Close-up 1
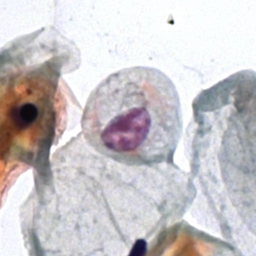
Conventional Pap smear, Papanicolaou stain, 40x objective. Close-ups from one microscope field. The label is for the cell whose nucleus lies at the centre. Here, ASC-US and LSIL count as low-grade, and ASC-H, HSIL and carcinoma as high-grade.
Interpretation: low-grade.
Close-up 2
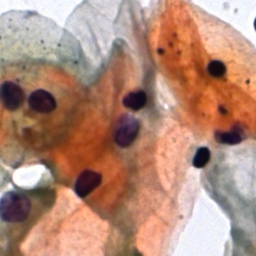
Read as negative for intraepithelial lesion or malignancy (NILM).
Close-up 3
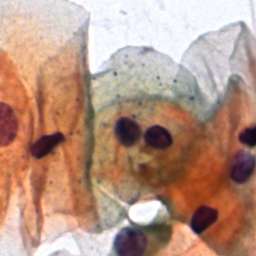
Negative for intraepithelial lesion or malignancy (NILM).
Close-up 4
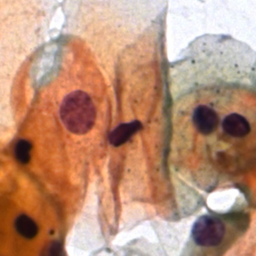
Seen here: negative for intraepithelial lesion or malignancy (NILM).
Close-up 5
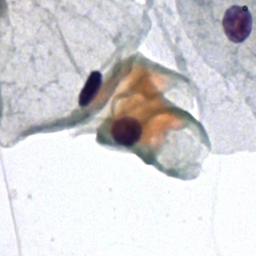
Negative for intraepithelial lesion or malignancy (NILM).
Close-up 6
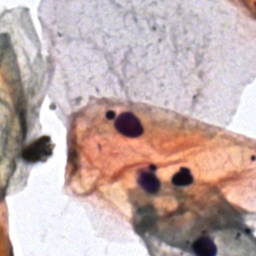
Classified as negative for intraepithelial lesion or malignancy (NILM).